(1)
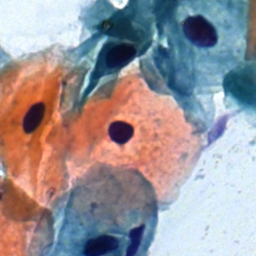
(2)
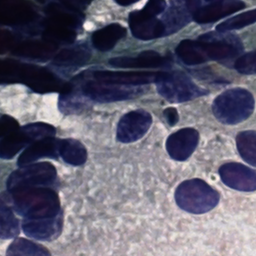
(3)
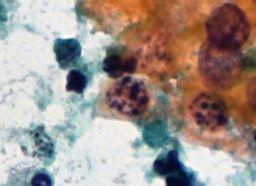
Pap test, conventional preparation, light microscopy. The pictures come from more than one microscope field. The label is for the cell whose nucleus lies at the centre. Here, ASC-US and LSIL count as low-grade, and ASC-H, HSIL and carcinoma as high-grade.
Image 1: negative (NILM)
Image 2: high-grade squamous abnormality (ASC-H, HSIL or carcinoma)
Image 3: high-grade squamous abnormality (ASC-H, HSIL or carcinoma)